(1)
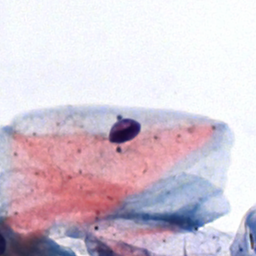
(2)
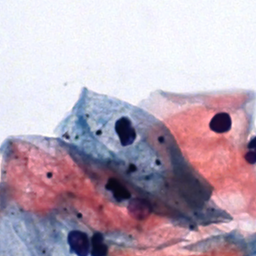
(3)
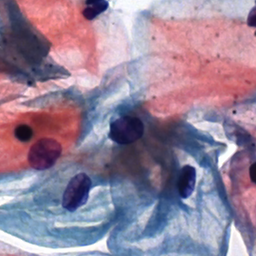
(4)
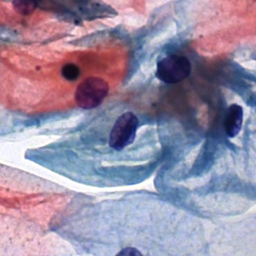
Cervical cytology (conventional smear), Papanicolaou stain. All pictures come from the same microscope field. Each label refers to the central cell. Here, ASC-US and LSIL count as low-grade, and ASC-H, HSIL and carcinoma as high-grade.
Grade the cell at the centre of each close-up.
Image 1: negative (NILM)
Image 2: negative (NILM)
Image 3: negative (NILM)
Image 4: negative (NILM)